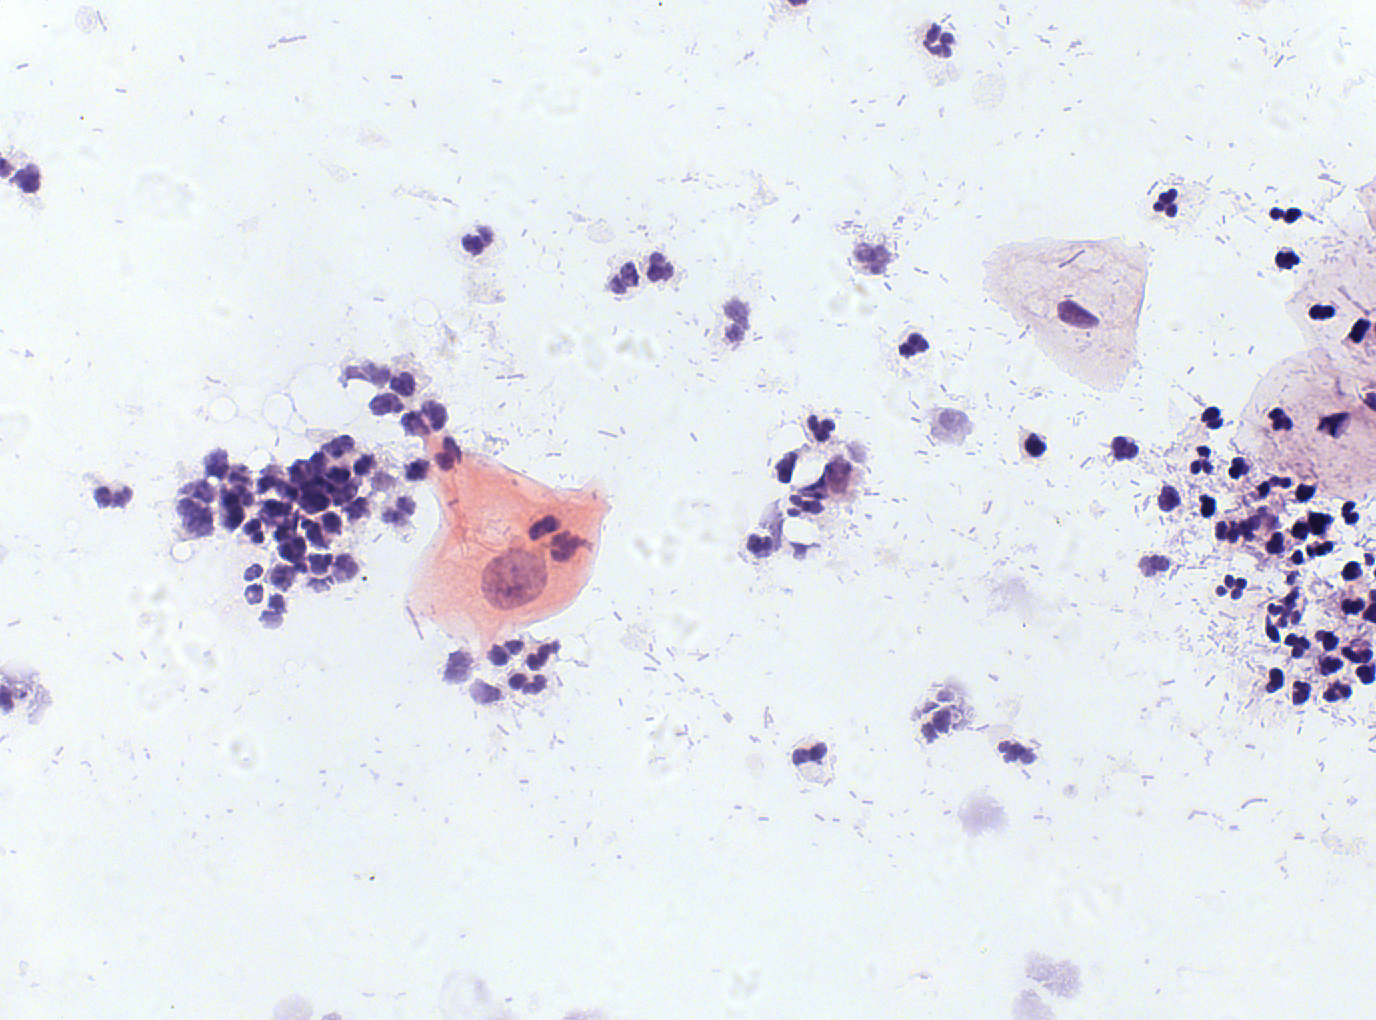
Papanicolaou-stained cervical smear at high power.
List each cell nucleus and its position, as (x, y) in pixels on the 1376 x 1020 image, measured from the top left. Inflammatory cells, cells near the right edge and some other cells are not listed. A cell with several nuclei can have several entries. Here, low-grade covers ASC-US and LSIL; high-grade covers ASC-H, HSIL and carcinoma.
Low-grade range, ASC-US to LSIL: (515, 584)
Negative (NILM): (1080, 322)
Listed nuclei by grade: 1 NILM and 1 low-grade.
Highest grade among these cells: atypical or low-grade squamous change (ASC-US or LSIL).